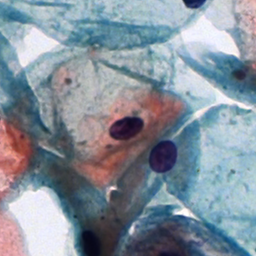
Conventional Pap smear, Papanicolaou stain, 40x objective.
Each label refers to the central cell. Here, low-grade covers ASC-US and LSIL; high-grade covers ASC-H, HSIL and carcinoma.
Interpretation: negative (NILM).